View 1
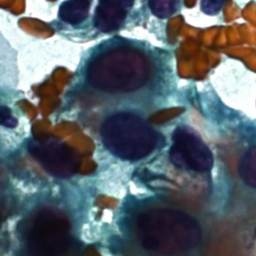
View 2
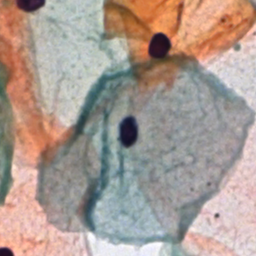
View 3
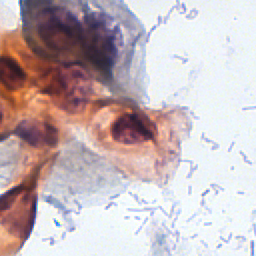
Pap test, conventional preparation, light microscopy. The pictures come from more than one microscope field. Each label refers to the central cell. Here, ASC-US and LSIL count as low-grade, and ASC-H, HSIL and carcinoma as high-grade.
{"view_1": "high-grade", "view_2": "NILM", "view_3": "low-grade"}